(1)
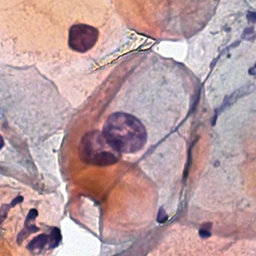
Papanicolaou-stained cervical smear at high power.
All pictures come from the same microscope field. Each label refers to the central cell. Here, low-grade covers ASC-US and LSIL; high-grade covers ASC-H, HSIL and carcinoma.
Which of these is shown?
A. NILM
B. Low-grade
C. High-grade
B. Low-grade
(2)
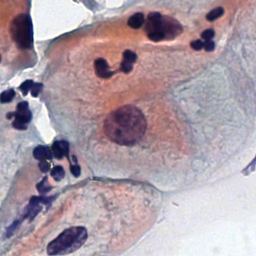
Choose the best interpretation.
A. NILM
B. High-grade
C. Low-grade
A. NILM
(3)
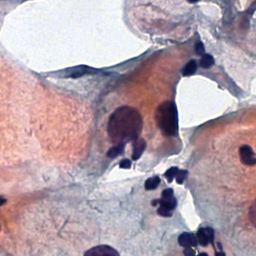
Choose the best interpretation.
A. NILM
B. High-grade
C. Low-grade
A. NILM